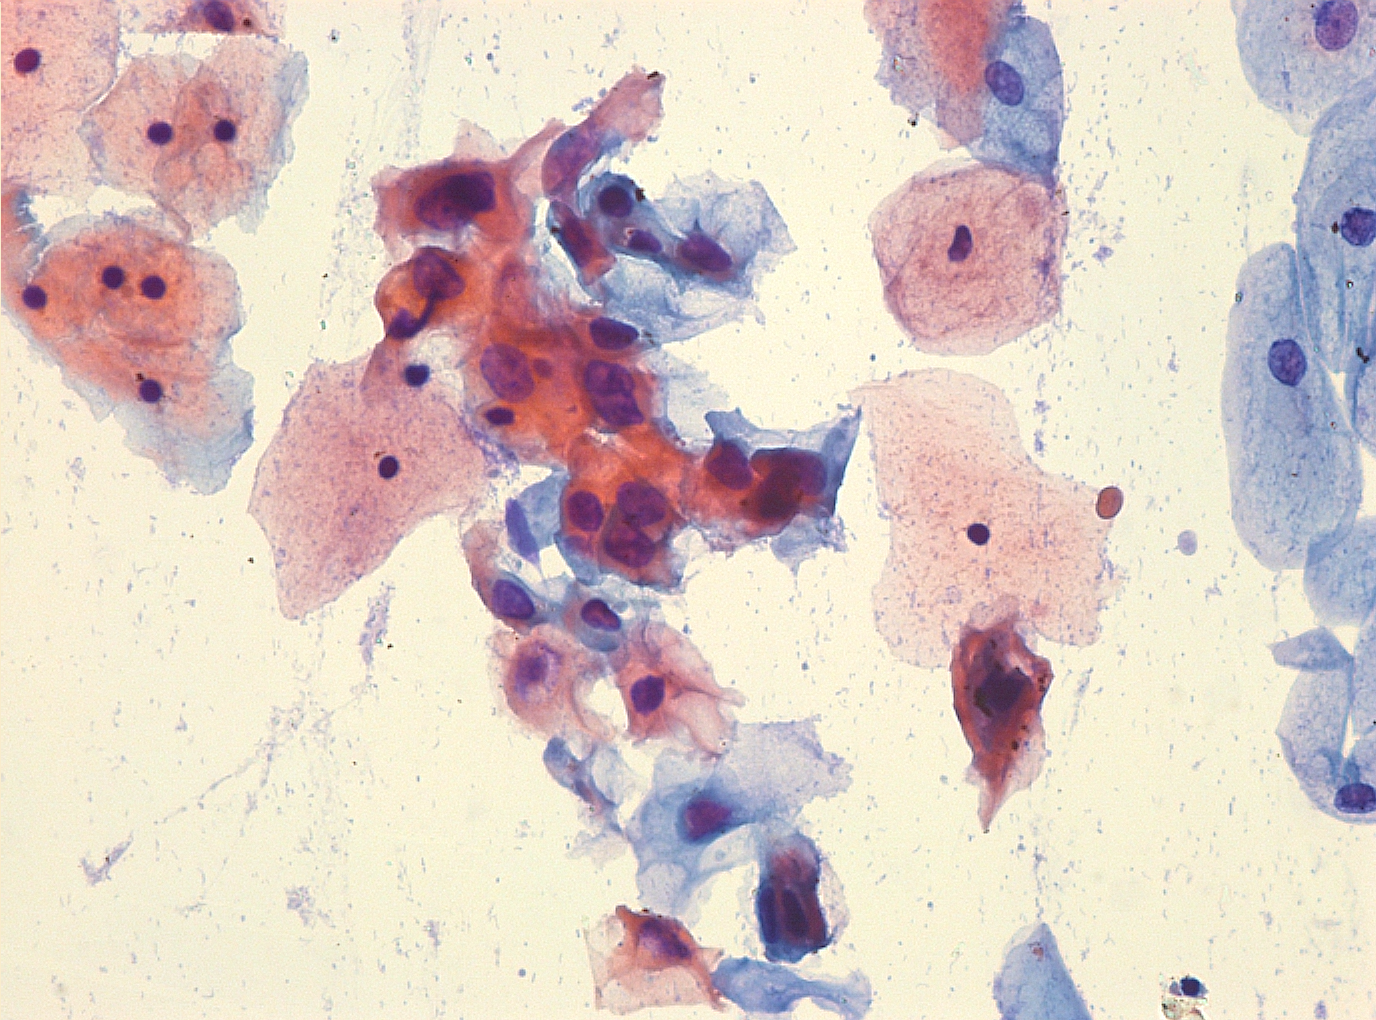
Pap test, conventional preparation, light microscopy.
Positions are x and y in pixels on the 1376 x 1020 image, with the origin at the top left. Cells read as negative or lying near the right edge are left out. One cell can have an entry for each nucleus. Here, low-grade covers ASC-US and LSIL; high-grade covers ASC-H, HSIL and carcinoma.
1. Low-grade: x=1007, y=84
2. Low-grade: x=469, y=188
3. Low-grade: x=615, y=200
4. Low-grade: x=450, y=202
5. Low-grade: x=645, y=242
6. Low-grade: x=579, y=246
7. Low-grade: x=708, y=250
8. Low-grade: x=435, y=278
9. Low-grade: x=613, y=330
10. Low-grade: x=505, y=372
11. Low-grade: x=612, y=379
12. Low-grade: x=613, y=402
13. Low-grade: x=729, y=470
14. Low-grade: x=814, y=470
15. Low-grade: x=778, y=495
16. Low-grade: x=645, y=502
17. Low-grade: x=589, y=509
18. Low-grade: x=629, y=544
19. Low-grade: x=508, y=603
20. Low-grade: x=604, y=617
21. Low-grade: x=1002, y=688
22. Low-grade: x=649, y=693
23. Low-grade: x=705, y=818
24. Low-grade: x=795, y=911
25. Low-grade: x=765, y=914
26. Low-grade: x=668, y=941
Highest grade among these cells: low-grade range, ASC-US to LSIL.